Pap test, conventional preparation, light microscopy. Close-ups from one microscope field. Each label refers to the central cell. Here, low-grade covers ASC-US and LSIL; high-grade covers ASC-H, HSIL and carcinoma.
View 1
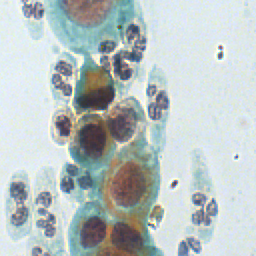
Seen here: high-grade squamous abnormality (ASC-H, HSIL or carcinoma).
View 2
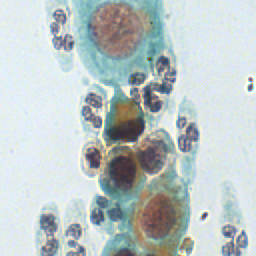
Interpretation: high-grade squamous abnormality (ASC-H, HSIL or carcinoma).